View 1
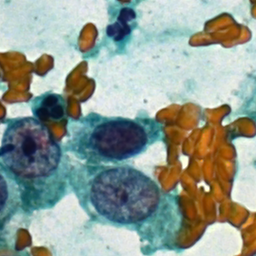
Papanicolaou-stained cervical smear at high power.
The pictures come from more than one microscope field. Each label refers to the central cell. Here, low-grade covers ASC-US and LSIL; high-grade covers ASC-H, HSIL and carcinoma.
Seen here: high-grade squamous abnormality (ASC-H, HSIL or carcinoma).
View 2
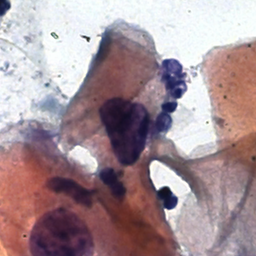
Read as low-grade.
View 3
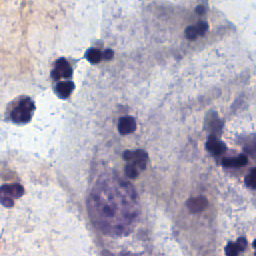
Read as NILM.
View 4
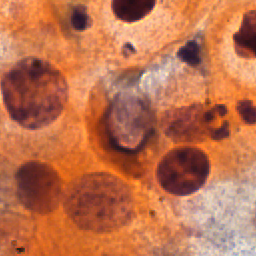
Interpretation: low-grade.
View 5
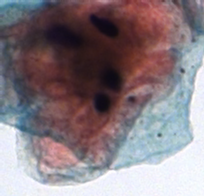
Seen here: NILM.
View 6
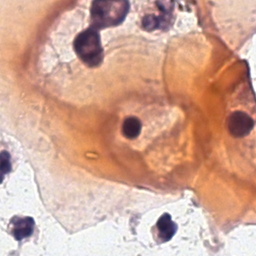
Seen here: NILM.
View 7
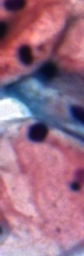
Seen here: NILM.
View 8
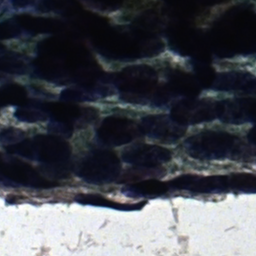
Seen here: high-grade squamous abnormality (ASC-H, HSIL or carcinoma).